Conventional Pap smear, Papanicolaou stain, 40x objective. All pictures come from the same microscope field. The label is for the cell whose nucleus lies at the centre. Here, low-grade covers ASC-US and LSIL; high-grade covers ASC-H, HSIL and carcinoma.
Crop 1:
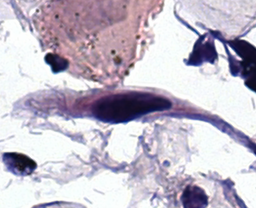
Interpretation: atypical or low-grade squamous change (ASC-US or LSIL).
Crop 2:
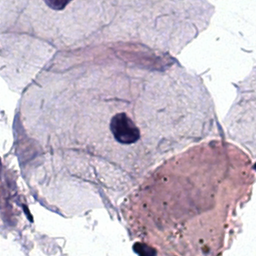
Read as NILM.
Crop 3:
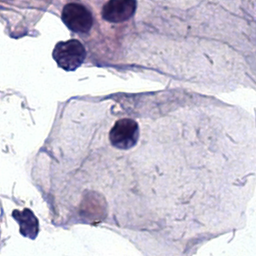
Seen here: NILM.
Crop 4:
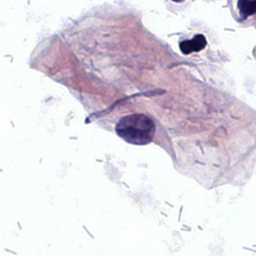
Read as NILM.
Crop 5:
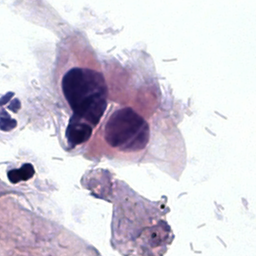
Classified as atypical or low-grade squamous change (ASC-US or LSIL).
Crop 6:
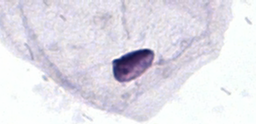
NILM.